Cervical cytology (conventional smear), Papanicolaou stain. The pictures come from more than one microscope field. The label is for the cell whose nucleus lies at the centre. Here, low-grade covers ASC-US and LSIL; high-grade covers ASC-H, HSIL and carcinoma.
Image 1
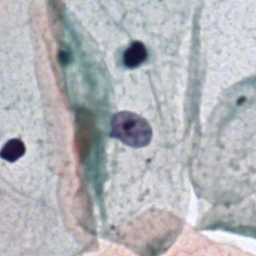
Classified as NILM.
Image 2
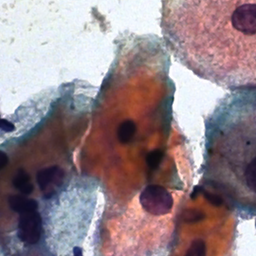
NILM.
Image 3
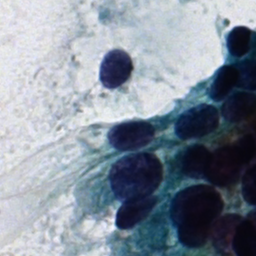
Seen here: high-grade squamous abnormality (ASC-H, HSIL or carcinoma).
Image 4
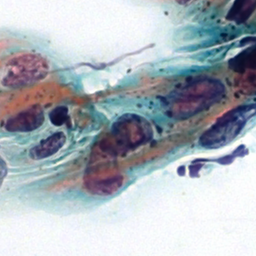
High-grade squamous abnormality (ASC-H, HSIL or carcinoma).